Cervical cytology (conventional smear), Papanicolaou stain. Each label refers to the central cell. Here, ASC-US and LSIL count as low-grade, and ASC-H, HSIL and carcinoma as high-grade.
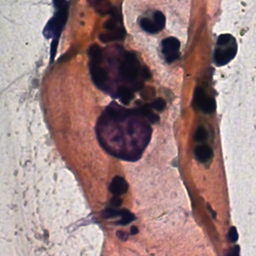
Low-grade (ASC-US or LSIL).